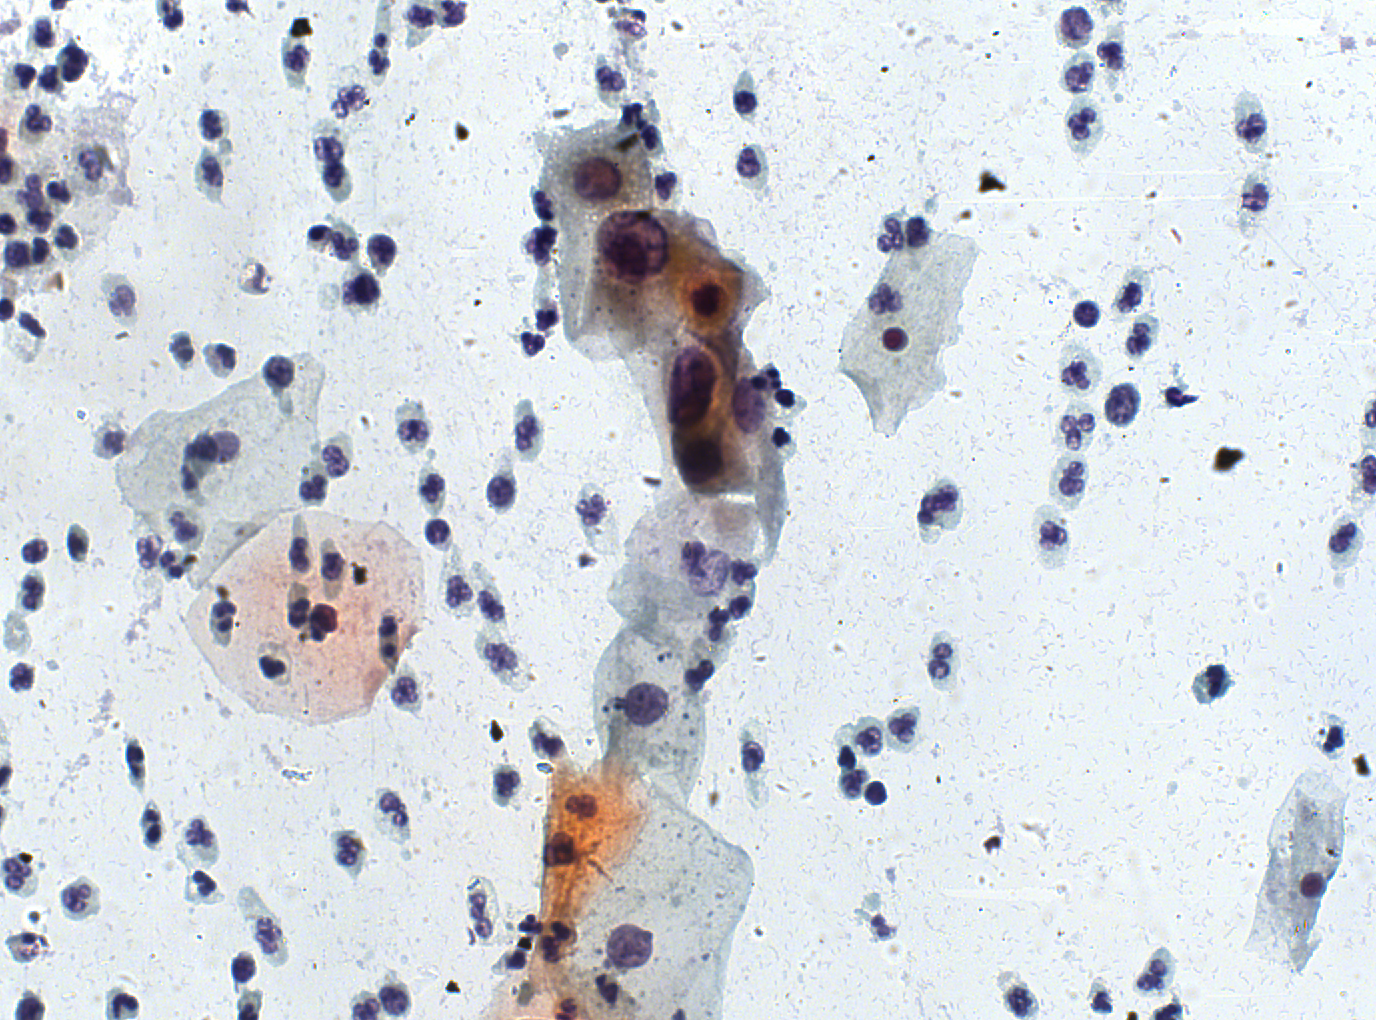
Papanicolaou-stained cervical smear at high power.
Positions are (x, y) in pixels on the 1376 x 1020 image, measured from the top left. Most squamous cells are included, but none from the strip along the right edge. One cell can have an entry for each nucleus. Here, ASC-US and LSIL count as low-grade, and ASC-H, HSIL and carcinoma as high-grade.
- (602, 174): low-grade
- (632, 245): low-grade
- (618, 258): low-grade
- (710, 302): low-grade
- (892, 341): NILM
- (698, 388): low-grade
- (752, 405): low-grade
- (227, 445): NILM
- (709, 459): low-grade
- (709, 575): NILM
- (319, 612): NILM
- (647, 702): NILM
- (588, 802): NILM
- (634, 942): NILM
Most severe finding listed: atypical or low-grade squamous change (ASC-US or LSIL).